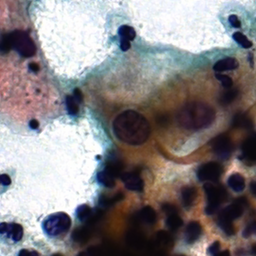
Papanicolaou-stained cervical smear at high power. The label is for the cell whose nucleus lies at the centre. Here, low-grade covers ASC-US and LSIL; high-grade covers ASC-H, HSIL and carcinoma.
Seen here: atypical or low-grade squamous change (ASC-US or LSIL).